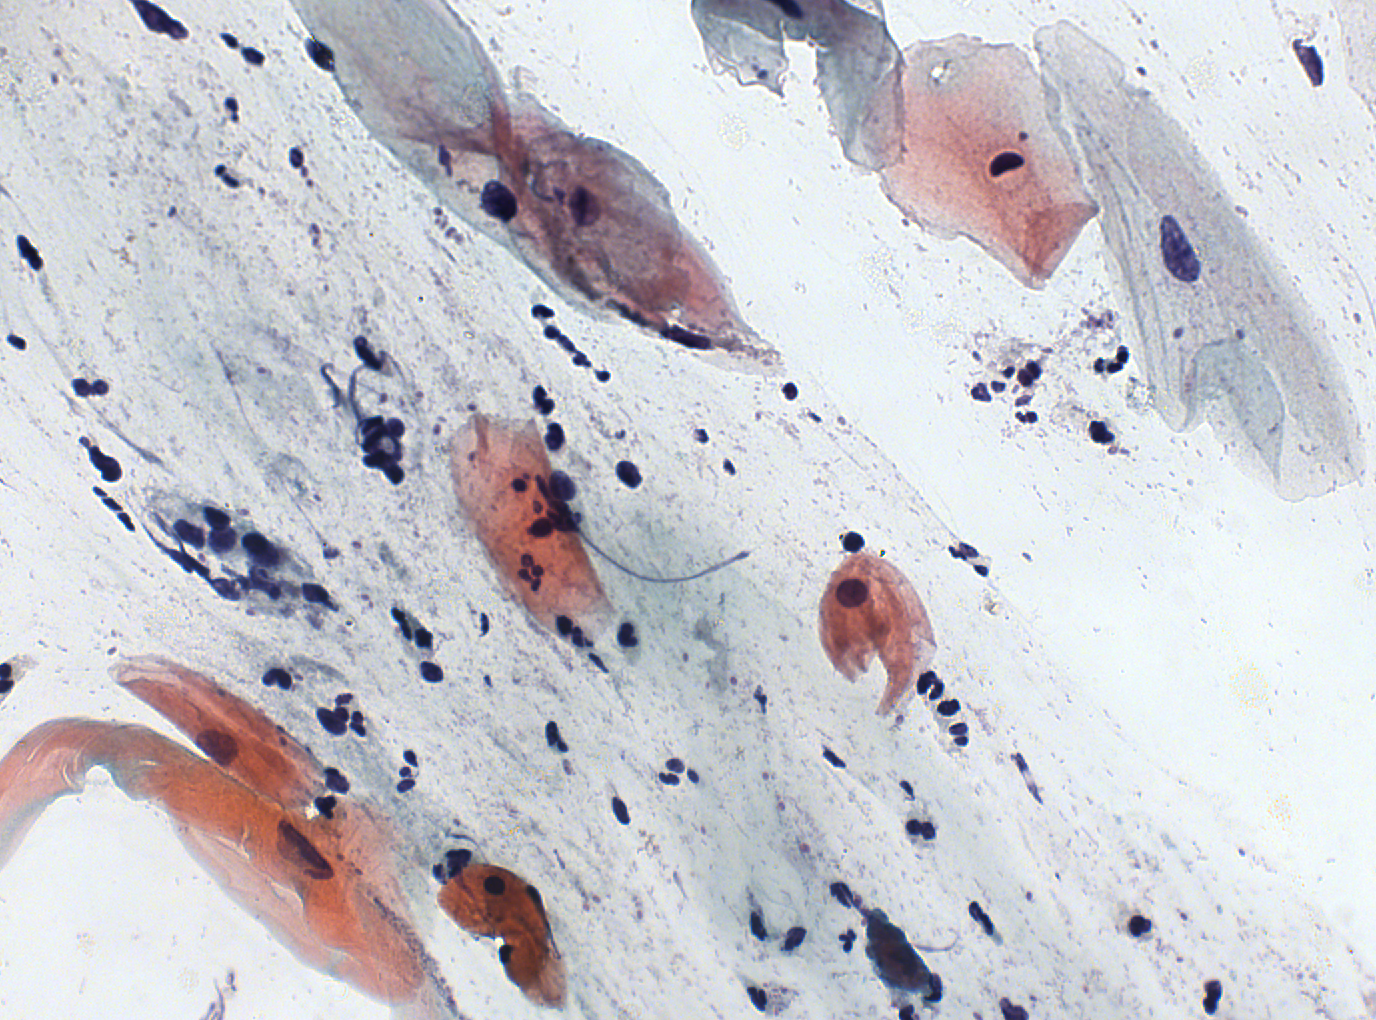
Conventional Pap smear, Papanicolaou stain, 40x objective.
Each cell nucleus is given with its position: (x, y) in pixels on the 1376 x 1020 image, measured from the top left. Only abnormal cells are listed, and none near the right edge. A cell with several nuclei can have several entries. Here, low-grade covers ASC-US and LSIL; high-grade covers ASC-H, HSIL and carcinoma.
Atypical or low-grade squamous change (ASC-US or LSIL): (1180, 250); (220, 742); (300, 857)
Highest grade among these cells: low-grade (ASC-US or LSIL).